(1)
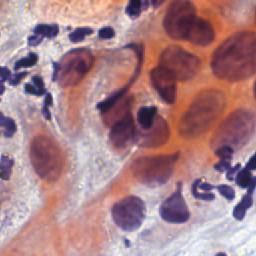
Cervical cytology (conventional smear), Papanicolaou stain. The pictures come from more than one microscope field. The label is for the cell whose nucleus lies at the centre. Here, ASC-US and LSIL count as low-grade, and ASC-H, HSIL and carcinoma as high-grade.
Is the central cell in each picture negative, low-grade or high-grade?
Negative for intraepithelial lesion or malignancy (NILM).
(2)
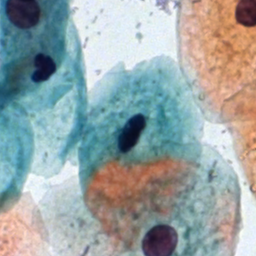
Seen here: negative for intraepithelial lesion or malignancy (NILM).
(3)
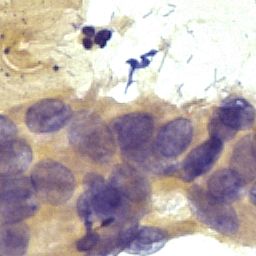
Read as negative for intraepithelial lesion or malignancy (NILM).
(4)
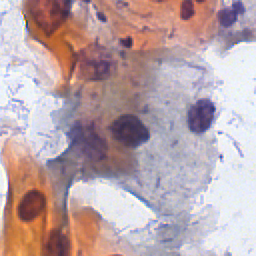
Interpretation: negative for intraepithelial lesion or malignancy (NILM).